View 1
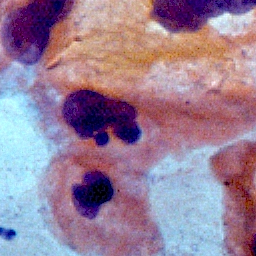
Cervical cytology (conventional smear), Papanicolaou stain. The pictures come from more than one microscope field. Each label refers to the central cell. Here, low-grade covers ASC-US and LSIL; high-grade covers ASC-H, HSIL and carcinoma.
{"grade": "low-grade"}
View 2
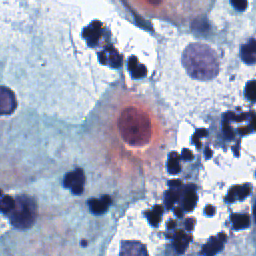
{"grade": "NILM"}
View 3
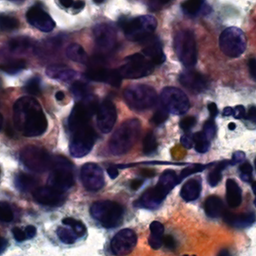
{"grade": "high-grade"}
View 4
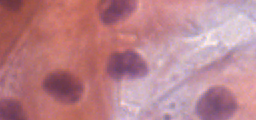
{"grade": "NILM"}
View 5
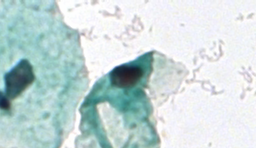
{"grade": "NILM"}
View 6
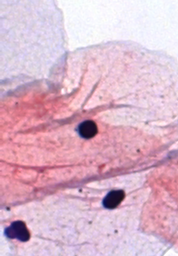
{"grade": "NILM"}
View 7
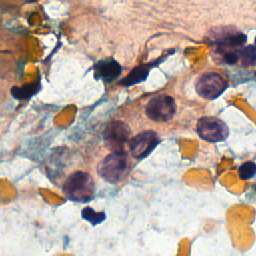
{"grade": "NILM"}
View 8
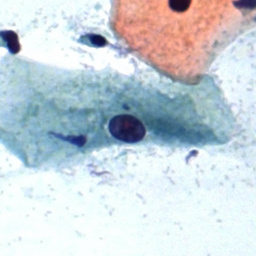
{"grade": "NILM"}